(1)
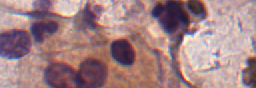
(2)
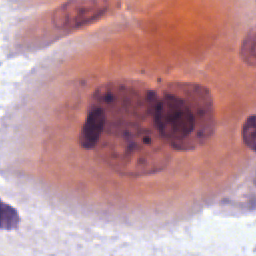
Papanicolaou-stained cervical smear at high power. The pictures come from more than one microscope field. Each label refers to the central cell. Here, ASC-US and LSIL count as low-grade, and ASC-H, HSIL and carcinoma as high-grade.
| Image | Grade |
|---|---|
| 1 | negative (NILM) |
| 2 | low-grade range, ASC-US to LSIL |